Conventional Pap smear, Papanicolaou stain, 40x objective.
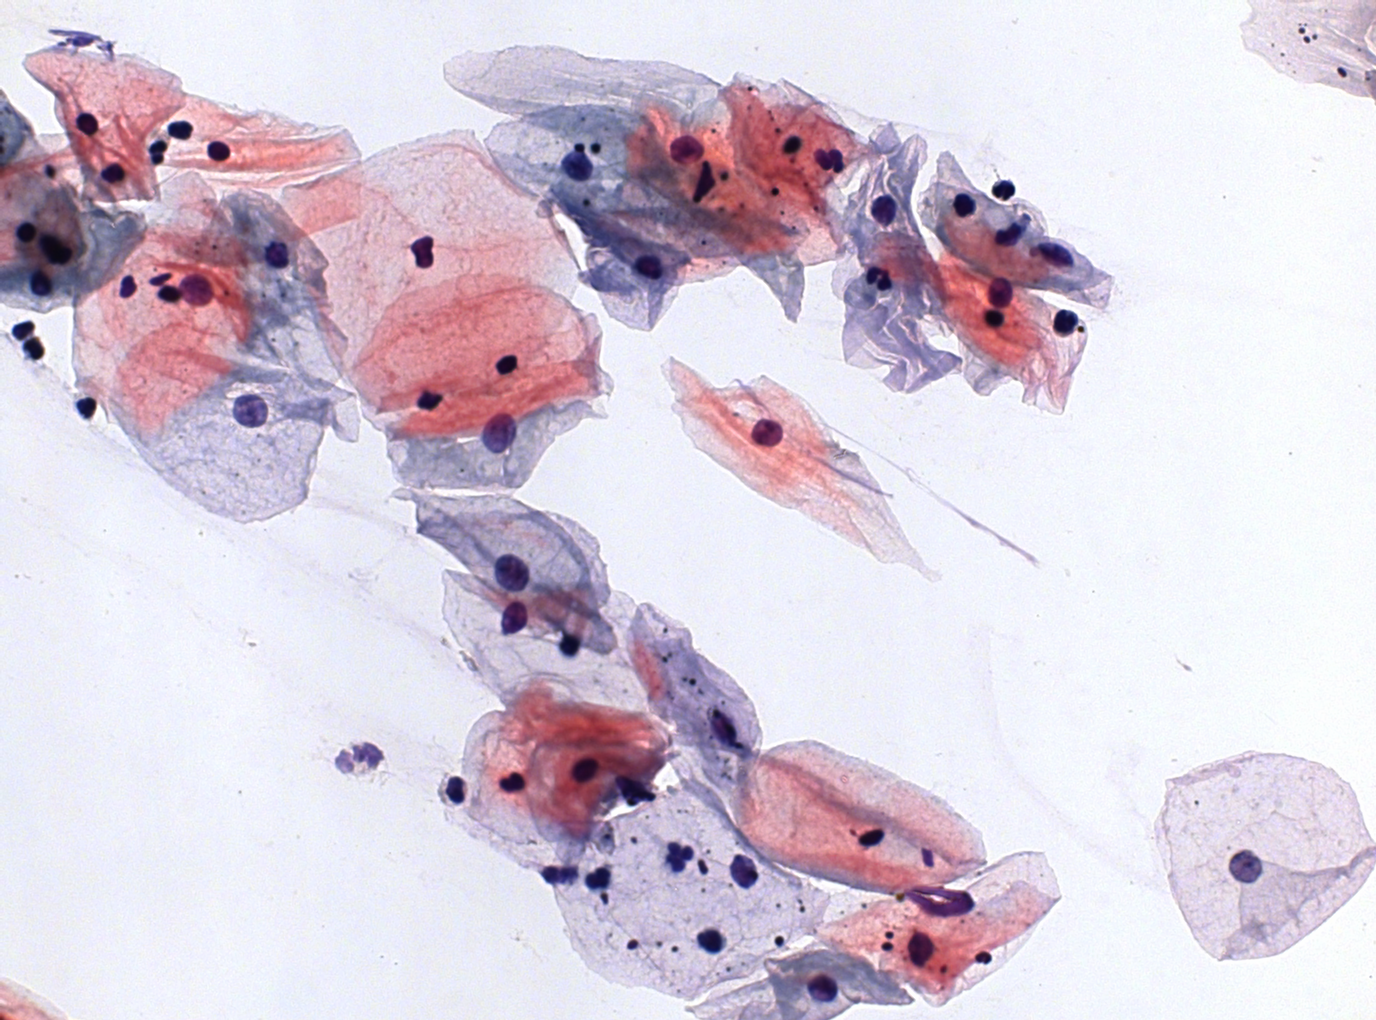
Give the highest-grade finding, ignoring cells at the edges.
Negative for intraepithelial lesion or malignancy (NILM).
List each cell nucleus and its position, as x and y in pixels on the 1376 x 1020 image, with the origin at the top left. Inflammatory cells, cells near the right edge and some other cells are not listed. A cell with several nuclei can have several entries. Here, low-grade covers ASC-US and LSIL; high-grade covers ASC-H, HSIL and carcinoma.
NILM at x=89, y=123
NILM at x=183, y=124
NILM at x=793, y=144
NILM at x=214, y=145
NILM at x=688, y=150
NILM at x=578, y=165
NILM at x=113, y=169
NILM at x=964, y=203
NILM at x=892, y=207
NILM at x=23, y=227
NILM at x=1055, y=248
NILM at x=273, y=250
NILM at x=58, y=253
NILM at x=424, y=254
NILM at x=648, y=269
NILM at x=39, y=281
NILM at x=200, y=283
NILM at x=1000, y=300
NILM at x=988, y=315
NILM at x=510, y=362
NILM at x=258, y=409
NILM at x=775, y=425
NILM at x=504, y=432
NILM at x=515, y=571
NILM at x=519, y=606
NILM at x=572, y=641
NILM at x=720, y=716
NILM at x=587, y=761
NILM at x=874, y=831
NILM at x=1246, y=864
NILM at x=753, y=866
NILM at x=709, y=939
NILM at x=923, y=948
NILM at x=818, y=977